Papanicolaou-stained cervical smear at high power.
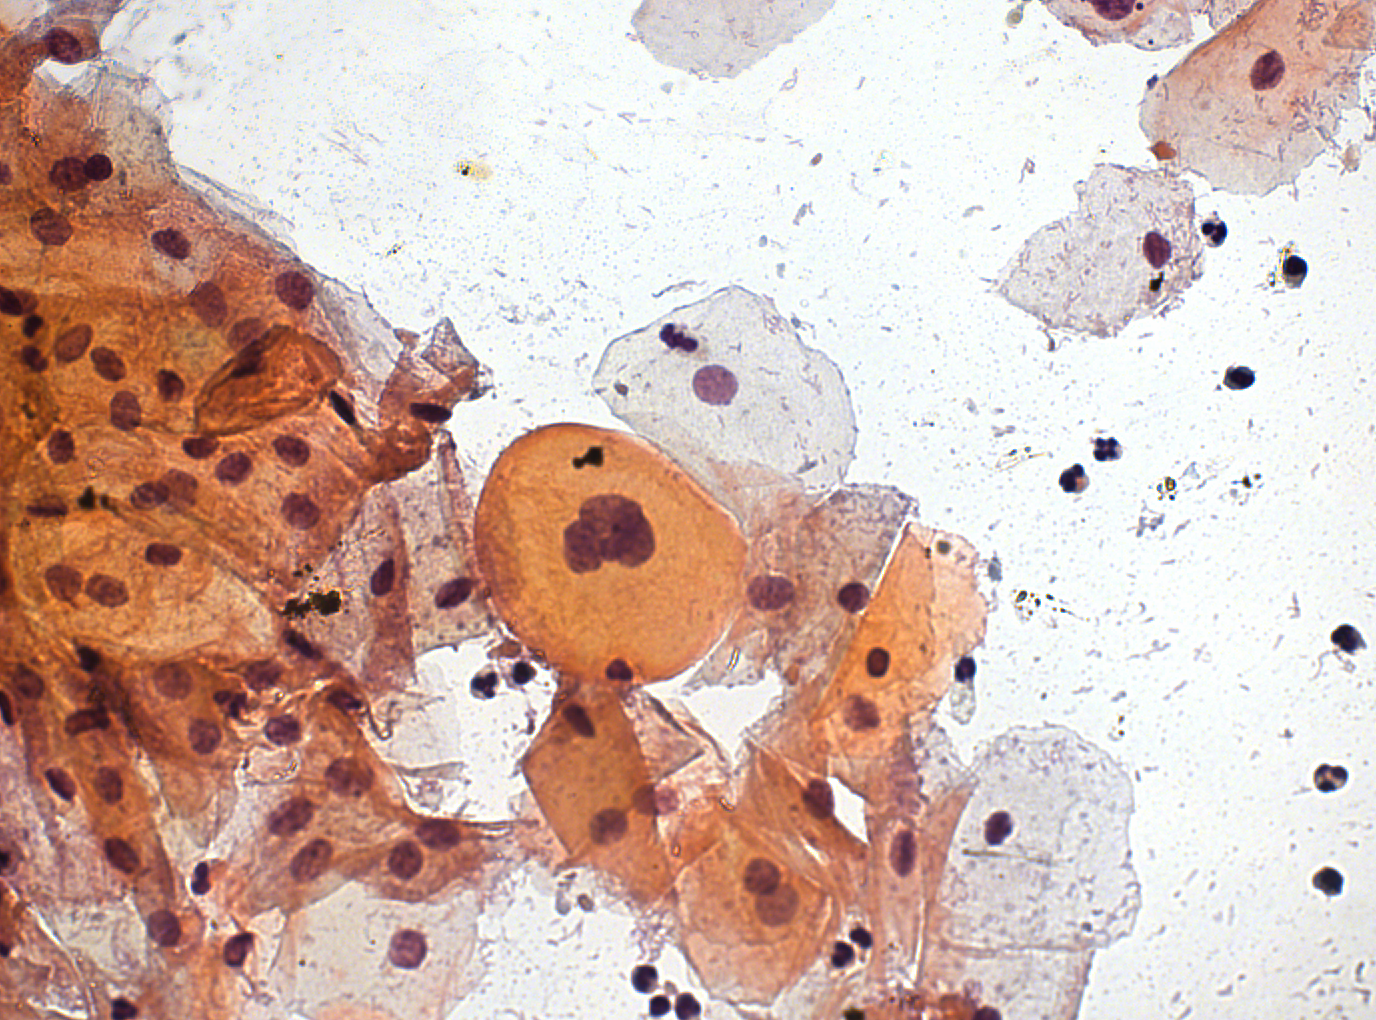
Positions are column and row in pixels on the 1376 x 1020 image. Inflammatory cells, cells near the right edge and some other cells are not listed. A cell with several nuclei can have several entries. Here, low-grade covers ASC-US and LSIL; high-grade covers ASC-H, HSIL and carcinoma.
- column 72, row 54: NILM
- column 1267, row 64: NILM
- column 70, row 164: NILM
- column 94, row 167: NILM
- column 48, row 230: NILM
- column 173, row 245: NILM
- column 1170, row 253: NILM
- column 315, row 280: NILM
- column 218, row 294: NILM
- column 252, row 328: NILM
- column 70, row 340: NILM
- column 103, row 355: NILM
- column 718, row 382: NILM
- column 175, row 391: NILM
- column 123, row 405: NILM
- column 440, row 413: NILM
- column 203, row 441: NILM
- column 285, row 445: NILM
- column 59, row 450: NILM
- column 229, row 462: NILM
- column 154, row 487: NILM
- column 50, row 498: NILM
- column 613, row 506: low-grade
- column 295, row 510: NILM
- column 639, row 544: low-grade
- column 158, row 546: NILM
- column 588, row 549: low-grade
- column 72, row 570: NILM
- column 377, row 570: NILM
- column 120, row 588: NILM
- column 453, row 588: NILM
- column 778, row 589: NILM
- column 848, row 592: NILM
- column 174, row 665: NILM
- column 872, row 665: NILM
- column 263, row 674: NILM
- column 32, row 681: NILM
- column 103, row 694: NILM
- column 334, row 697: NILM
- column 864, row 707: NILM
- column 80, row 717: NILM
- column 580, row 721: NILM
- column 282, row 722: NILM
- column 212, row 734: NILM
- column 60, row 775: NILM
- column 344, row 780: NILM
- column 103, row 781: NILM
- column 665, row 804: NILM
- column 825, row 804: NILM
- column 304, row 815: NILM
- column 613, row 824: NILM
- column 992, row 825: NILM
- column 433, row 839: NILM
- column 323, row 849: NILM
- column 132, row 852: NILM
- column 385, row 860: NILM
- column 898, row 860: NILM
- column 763, row 876: NILM
- column 775, row 896: NILM
- column 173, row 927: NILM
- column 412, row 934: NILM
- column 230, row 954: NILM
Listed nuclei by grade: 59 NILM and 3 low-grade.
Most severe finding listed: low-grade (ASC-US or LSIL).